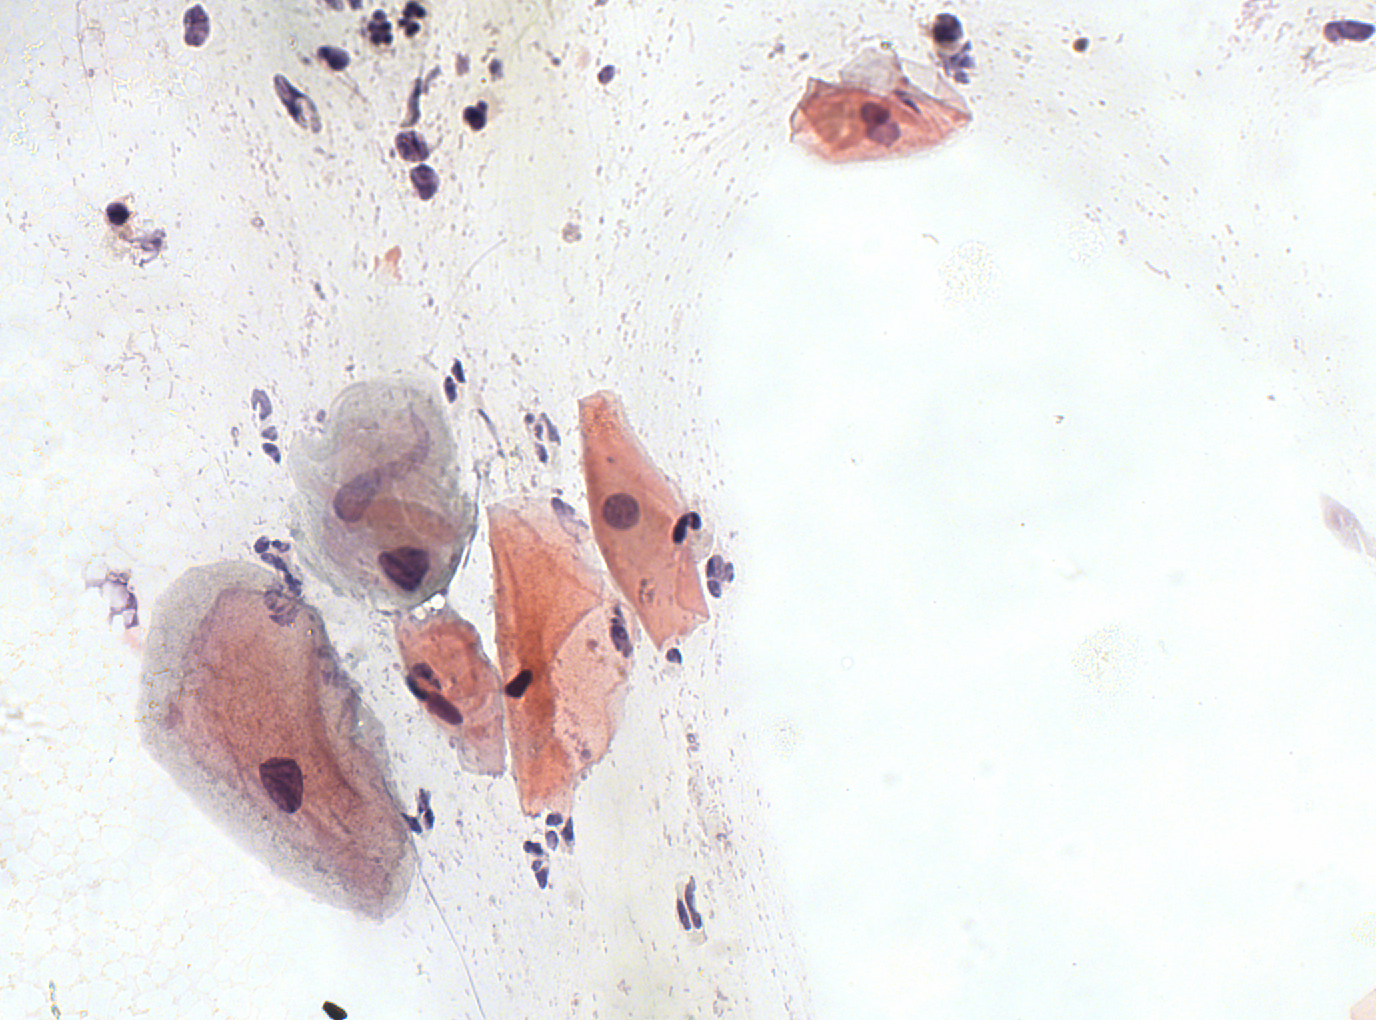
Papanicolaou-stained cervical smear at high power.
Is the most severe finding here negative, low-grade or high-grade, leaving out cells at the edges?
Low-grade (ASC-US or LSIL).
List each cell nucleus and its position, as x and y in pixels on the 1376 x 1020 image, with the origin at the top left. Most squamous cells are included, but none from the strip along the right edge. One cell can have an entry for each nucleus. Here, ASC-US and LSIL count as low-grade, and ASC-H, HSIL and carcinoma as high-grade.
- x=864, y=113: NILM
- x=875, y=130: NILM
- x=623, y=518: NILM
- x=409, y=565: low-grade
- x=513, y=678: NILM
- x=455, y=705: NILM
- x=278, y=775: low-grade